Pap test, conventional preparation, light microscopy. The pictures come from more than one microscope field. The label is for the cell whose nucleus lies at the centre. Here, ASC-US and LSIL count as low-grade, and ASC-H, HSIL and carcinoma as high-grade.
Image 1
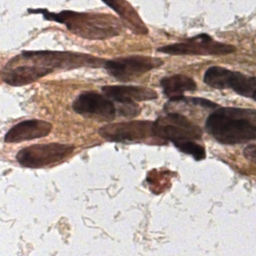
{"grade": "high-grade"}
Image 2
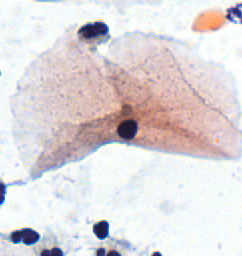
{"grade": "NILM"}
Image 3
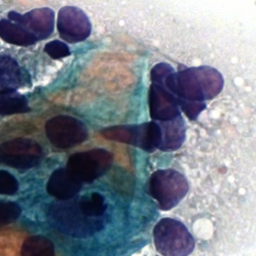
{"grade": "high-grade"}
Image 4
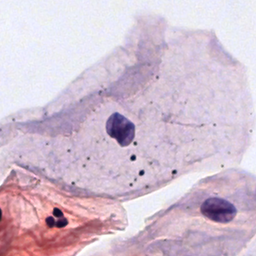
{"grade": "NILM"}
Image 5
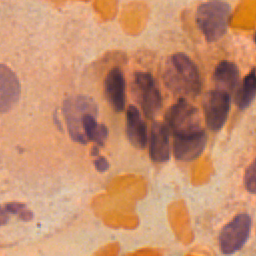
{"grade": "NILM"}
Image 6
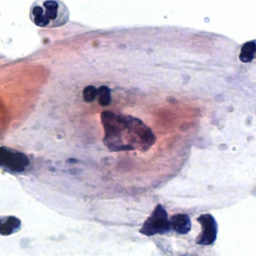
{"grade": "low-grade"}
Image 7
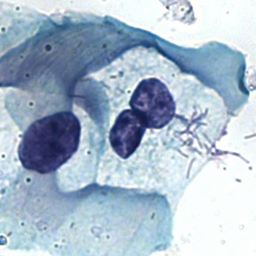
{"grade": "low-grade"}
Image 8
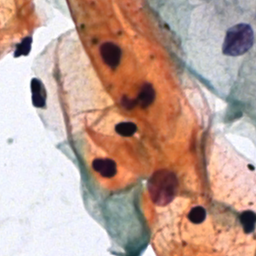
{"grade": "NILM"}